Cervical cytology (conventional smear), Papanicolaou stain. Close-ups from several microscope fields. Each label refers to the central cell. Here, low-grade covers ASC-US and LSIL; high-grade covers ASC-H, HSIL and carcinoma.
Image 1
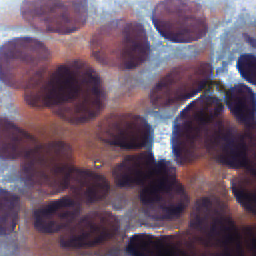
Interpretation: high-grade.
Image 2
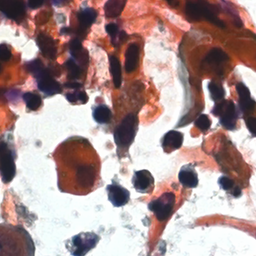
High-grade.
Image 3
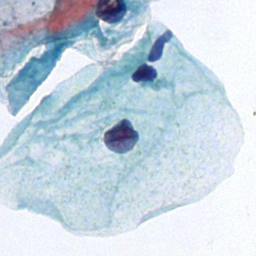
Negative (NILM).
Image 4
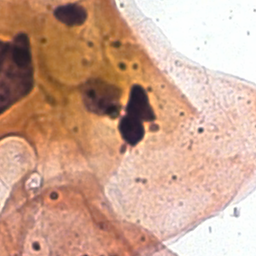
Classified as low-grade.
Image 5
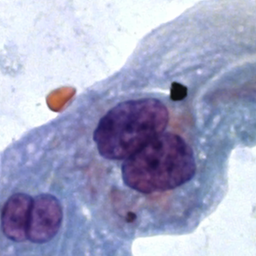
Seen here: low-grade.
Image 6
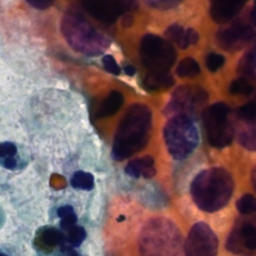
Seen here: high-grade.
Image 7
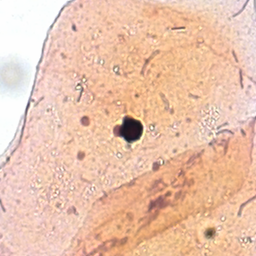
Classified as negative (NILM).
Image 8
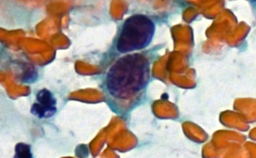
Read as high-grade.